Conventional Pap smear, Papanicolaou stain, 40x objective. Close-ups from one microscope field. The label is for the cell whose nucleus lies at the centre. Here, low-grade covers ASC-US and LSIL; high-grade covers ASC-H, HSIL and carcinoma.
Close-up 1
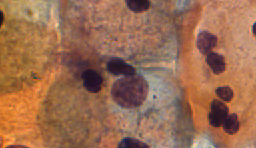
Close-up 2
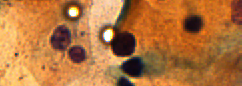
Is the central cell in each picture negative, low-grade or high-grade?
Close-up 1: negative for intraepithelial lesion or malignancy (NILM)
Close-up 2: negative for intraepithelial lesion or malignancy (NILM)